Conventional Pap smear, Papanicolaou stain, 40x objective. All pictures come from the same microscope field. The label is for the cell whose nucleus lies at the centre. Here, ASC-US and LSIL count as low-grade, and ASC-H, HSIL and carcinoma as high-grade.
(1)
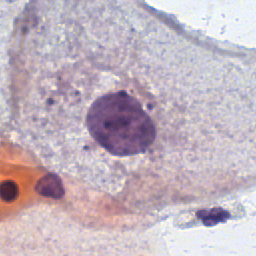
Read as low-grade range, ASC-US to LSIL.
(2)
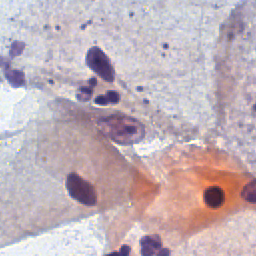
Seen here: negative (NILM).
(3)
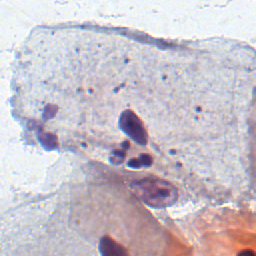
Negative (NILM).